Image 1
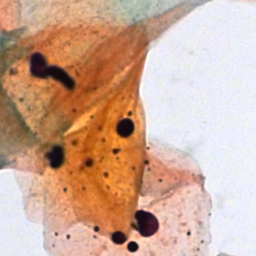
Papanicolaou-stained cervical smear at high power.
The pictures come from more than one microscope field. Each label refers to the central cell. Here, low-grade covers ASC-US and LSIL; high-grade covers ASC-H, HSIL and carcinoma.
{"grade": "NILM"}
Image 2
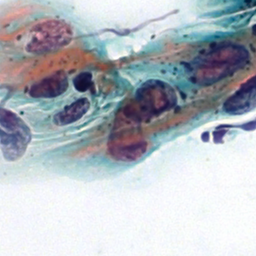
{"grade": "high-grade"}